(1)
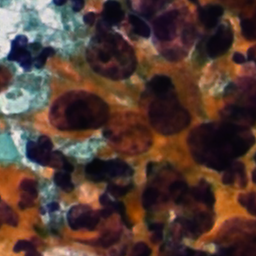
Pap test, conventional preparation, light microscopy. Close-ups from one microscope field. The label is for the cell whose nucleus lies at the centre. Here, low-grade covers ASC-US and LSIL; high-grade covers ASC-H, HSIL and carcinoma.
{"grade": "high-grade"}
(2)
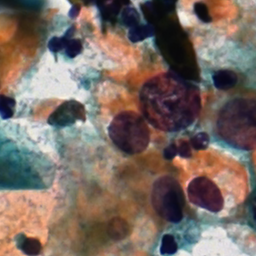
{"grade": "high-grade"}
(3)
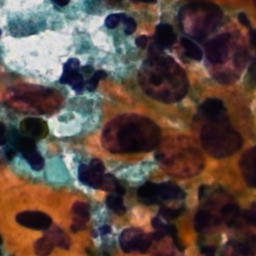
{"grade": "high-grade"}
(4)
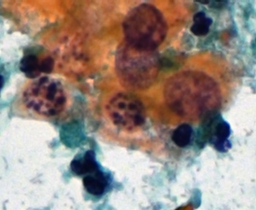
{"grade": "high-grade"}
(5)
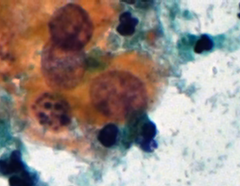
{"grade": "high-grade"}
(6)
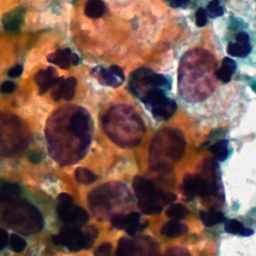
{"grade": "high-grade"}
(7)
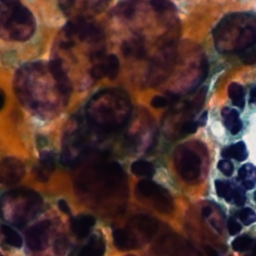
{"grade": "high-grade"}
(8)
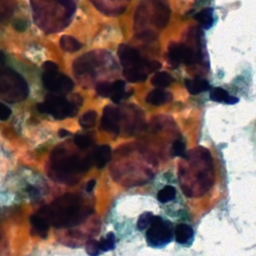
{"grade": "high-grade"}